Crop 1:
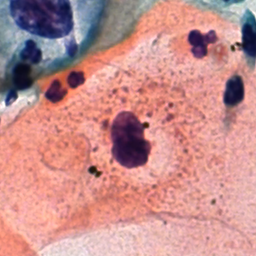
Conventional Pap smear, Papanicolaou stain, 40x objective.
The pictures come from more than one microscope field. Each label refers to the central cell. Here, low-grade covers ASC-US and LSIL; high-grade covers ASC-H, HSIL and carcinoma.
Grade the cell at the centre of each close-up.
Read as low-grade range, ASC-US to LSIL.
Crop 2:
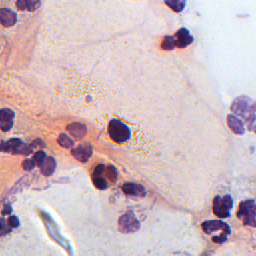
Seen here: NILM.
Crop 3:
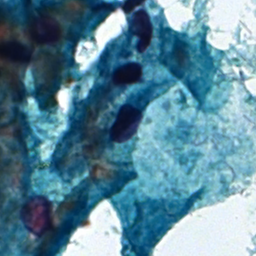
Read as NILM.
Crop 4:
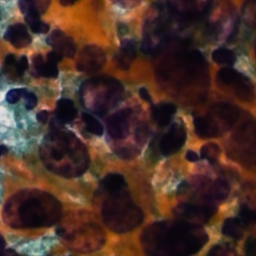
Seen here: high-grade (ASC-H or worse).